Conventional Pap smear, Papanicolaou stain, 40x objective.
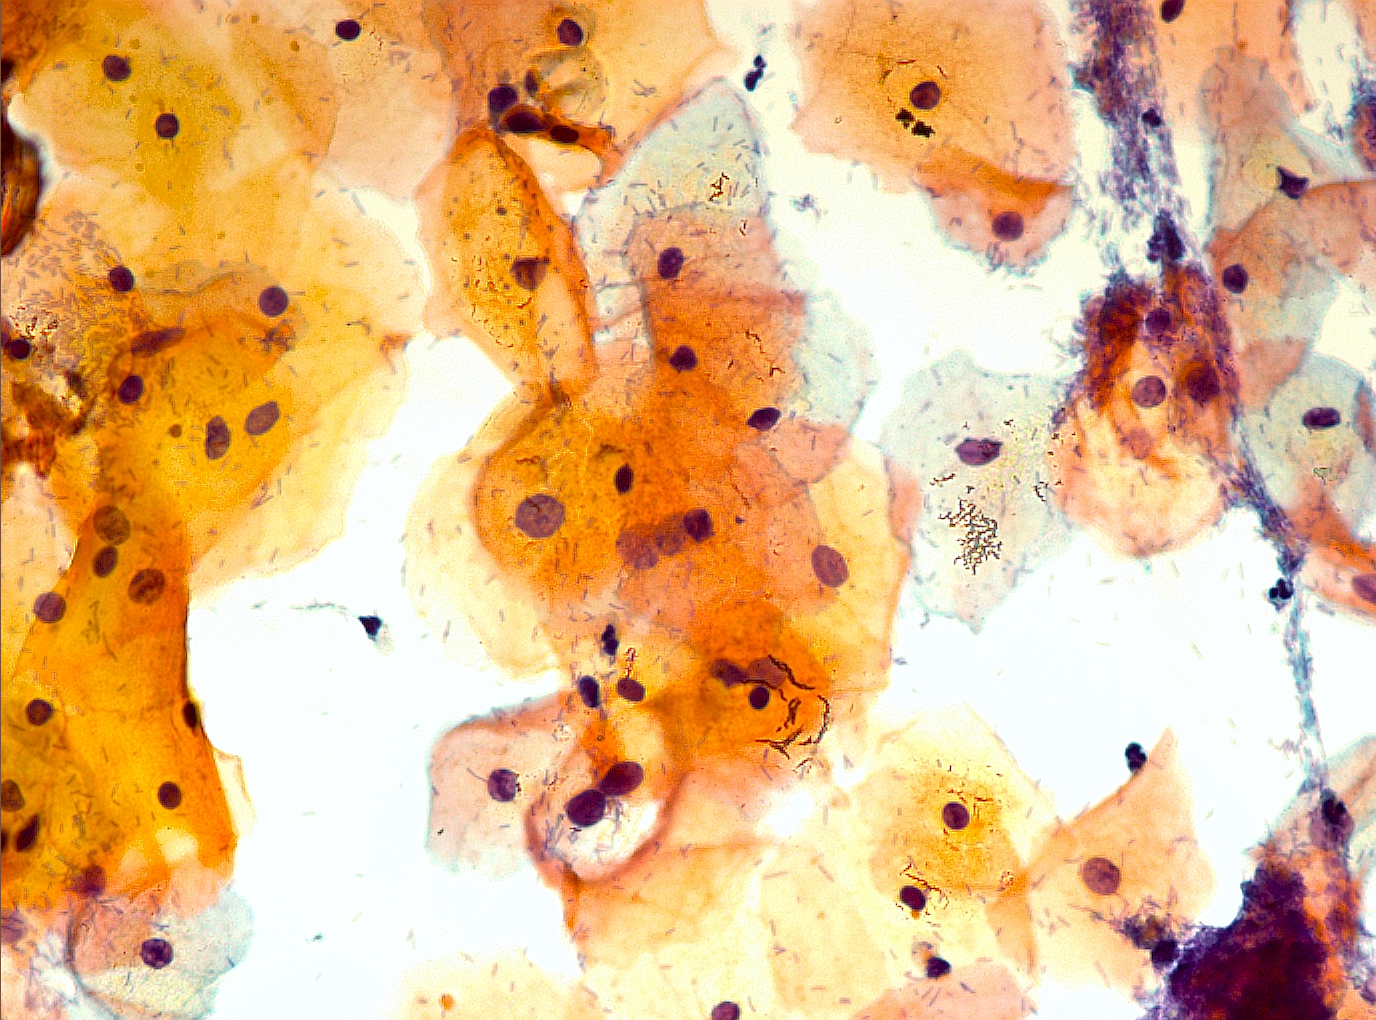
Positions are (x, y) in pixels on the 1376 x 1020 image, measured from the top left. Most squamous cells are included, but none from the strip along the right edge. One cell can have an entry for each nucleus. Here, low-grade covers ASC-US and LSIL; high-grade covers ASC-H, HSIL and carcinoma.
1. NILM: (1174, 4)
2. NILM: (349, 29)
3. NILM: (572, 34)
4. NILM: (114, 63)
5. NILM: (919, 94)
6. NILM: (164, 127)
7. NILM: (1012, 227)
8. NILM: (667, 262)
9. NILM: (528, 274)
10. NILM: (122, 276)
11. NILM: (1236, 276)
12. NILM: (275, 298)
13. NILM: (1158, 315)
14. NILM: (686, 359)
15. NILM: (1207, 382)
16. NILM: (135, 387)
17. NILM: (1146, 390)
18. NILM: (259, 415)
19. NILM: (762, 418)
20. NILM: (223, 432)
21. NILM: (975, 455)
22. NILM: (627, 479)
23. NILM: (111, 519)
24. NILM: (540, 523)
25. NILM: (700, 524)
26. NILM: (675, 530)
27. NILM: (644, 543)
28. NILM: (106, 560)
29. NILM: (830, 567)
30. NILM: (149, 579)
31. NILM: (52, 603)
32. NILM: (626, 693)
33. NILM: (759, 700)
34. NILM: (41, 712)
35. NILM: (192, 713)
36. Low-grade: (624, 775)
37. NILM: (504, 783)
38. NILM: (10, 795)
39. NILM: (175, 796)
40. Low-grade: (586, 806)
41. NILM: (955, 812)
42. NILM: (28, 832)
43. NILM: (1096, 871)
44. NILM: (88, 882)
45. NILM: (914, 892)
46. NILM: (151, 947)
47. NILM: (727, 1013)
Most severe finding listed: low-grade (ASC-US or LSIL).